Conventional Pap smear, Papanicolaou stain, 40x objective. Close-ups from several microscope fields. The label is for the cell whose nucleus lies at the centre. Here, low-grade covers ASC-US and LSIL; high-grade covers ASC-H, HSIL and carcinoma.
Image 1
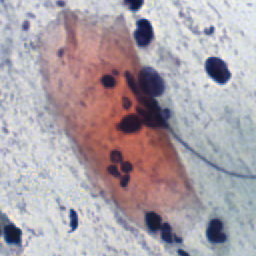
{"grade": "NILM"}
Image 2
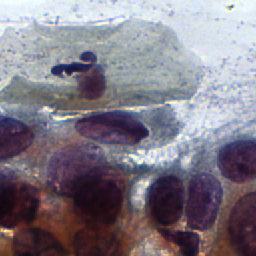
{"grade": "high-grade"}